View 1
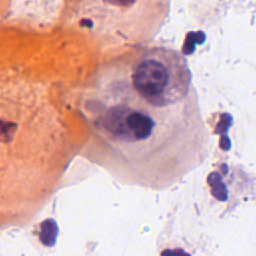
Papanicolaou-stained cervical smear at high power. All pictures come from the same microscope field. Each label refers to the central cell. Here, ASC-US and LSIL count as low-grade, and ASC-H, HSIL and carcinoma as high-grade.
Grade: low-grade
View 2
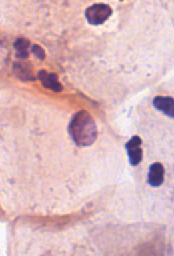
Grade: NILM
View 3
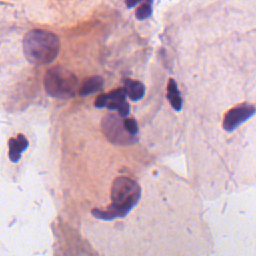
Grade: NILM
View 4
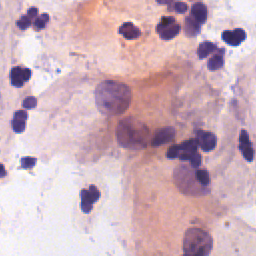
Grade: NILM